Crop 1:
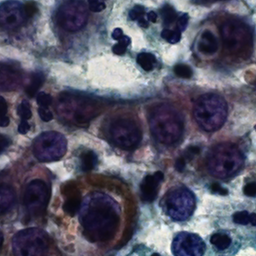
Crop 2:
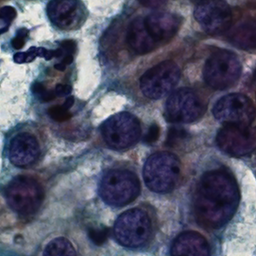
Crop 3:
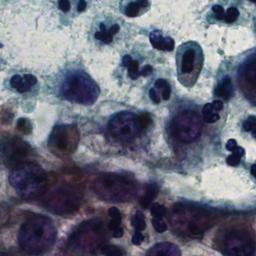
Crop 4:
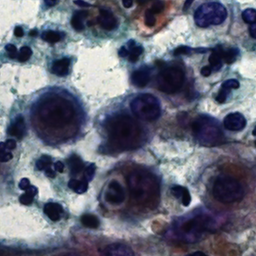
Papanicolaou-stained cervical smear at high power.
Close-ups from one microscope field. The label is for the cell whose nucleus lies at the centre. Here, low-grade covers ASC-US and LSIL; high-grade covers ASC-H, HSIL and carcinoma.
Crop 1: high-grade (ASC-H or worse)
Crop 2: high-grade (ASC-H or worse)
Crop 3: high-grade (ASC-H or worse)
Crop 4: high-grade (ASC-H or worse)